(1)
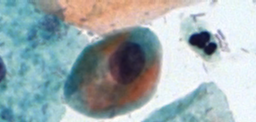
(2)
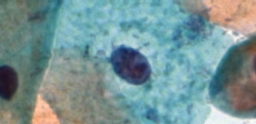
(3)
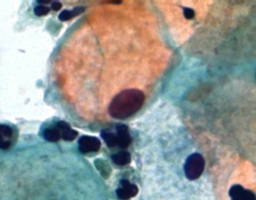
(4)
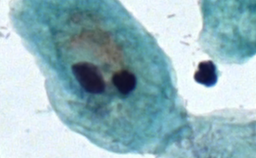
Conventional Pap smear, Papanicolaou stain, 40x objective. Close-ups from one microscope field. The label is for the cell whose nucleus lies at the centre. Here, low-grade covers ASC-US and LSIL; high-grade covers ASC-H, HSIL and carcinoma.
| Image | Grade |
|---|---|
| 1 | negative for intraepithelial lesion or malignancy (NILM) |
| 2 | negative for intraepithelial lesion or malignancy (NILM) |
| 3 | negative for intraepithelial lesion or malignancy (NILM) |
| 4 | negative for intraepithelial lesion or malignancy (NILM) |